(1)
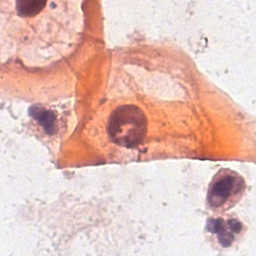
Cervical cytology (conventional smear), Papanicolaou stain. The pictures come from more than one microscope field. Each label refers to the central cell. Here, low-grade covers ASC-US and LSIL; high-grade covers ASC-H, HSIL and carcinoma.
Read as atypical or low-grade squamous change (ASC-US or LSIL).
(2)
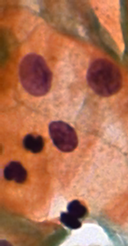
Seen here: negative for intraepithelial lesion or malignancy (NILM).
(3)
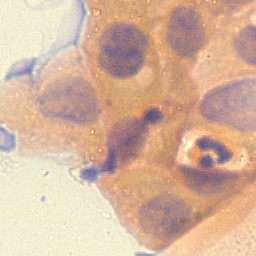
Read as atypical or low-grade squamous change (ASC-US or LSIL).
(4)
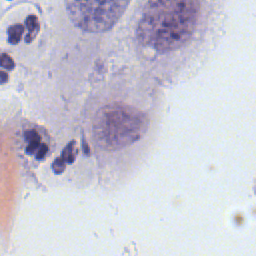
Seen here: atypical or low-grade squamous change (ASC-US or LSIL).
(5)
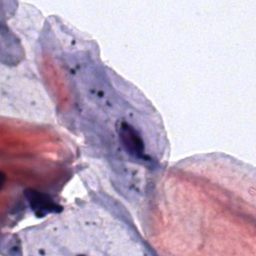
Seen here: negative for intraepithelial lesion or malignancy (NILM).